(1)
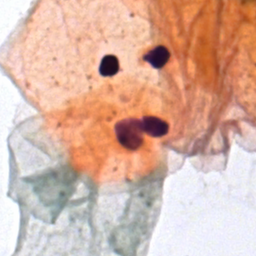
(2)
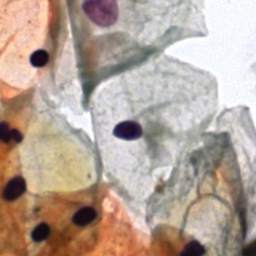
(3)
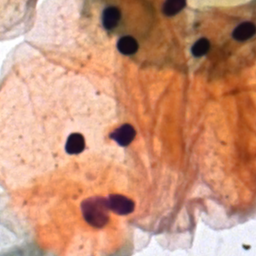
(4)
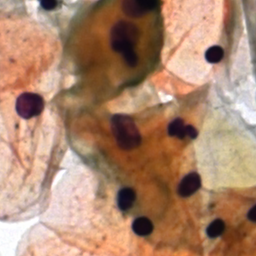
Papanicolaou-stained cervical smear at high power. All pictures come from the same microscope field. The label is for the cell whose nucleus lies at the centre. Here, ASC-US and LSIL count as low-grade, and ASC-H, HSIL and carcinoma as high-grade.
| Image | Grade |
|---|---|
| 1 | negative for intraepithelial lesion or malignancy (NILM) |
| 2 | negative for intraepithelial lesion or malignancy (NILM) |
| 3 | negative for intraepithelial lesion or malignancy (NILM) |
| 4 | negative for intraepithelial lesion or malignancy (NILM) |